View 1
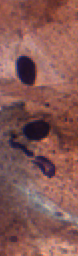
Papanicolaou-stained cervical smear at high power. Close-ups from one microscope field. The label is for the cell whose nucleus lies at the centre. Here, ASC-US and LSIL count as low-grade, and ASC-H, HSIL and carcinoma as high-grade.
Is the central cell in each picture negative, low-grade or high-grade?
Seen here: negative for intraepithelial lesion or malignancy (NILM).
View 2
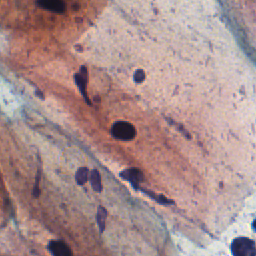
Read as negative for intraepithelial lesion or malignancy (NILM).